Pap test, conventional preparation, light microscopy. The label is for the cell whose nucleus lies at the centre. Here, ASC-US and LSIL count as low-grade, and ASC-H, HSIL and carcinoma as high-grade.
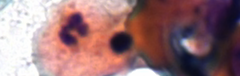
Classified as NILM.